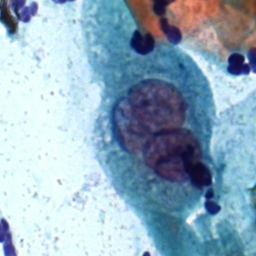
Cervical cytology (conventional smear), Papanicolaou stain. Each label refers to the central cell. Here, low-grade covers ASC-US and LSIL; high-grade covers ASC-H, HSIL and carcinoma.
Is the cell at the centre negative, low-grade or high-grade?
Interpretation: atypical or low-grade squamous change (ASC-US or LSIL).